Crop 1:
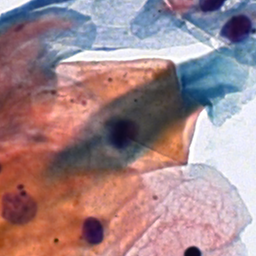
Papanicolaou-stained cervical smear at high power.
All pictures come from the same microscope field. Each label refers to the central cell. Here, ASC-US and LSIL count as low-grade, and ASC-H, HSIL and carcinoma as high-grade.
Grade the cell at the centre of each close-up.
Negative for intraepithelial lesion or malignancy (NILM).
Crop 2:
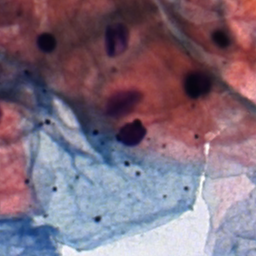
Negative for intraepithelial lesion or malignancy (NILM).
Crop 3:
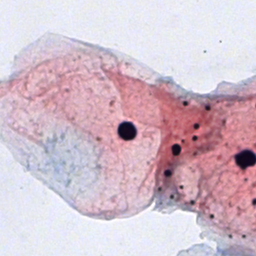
Classified as negative for intraepithelial lesion or malignancy (NILM).
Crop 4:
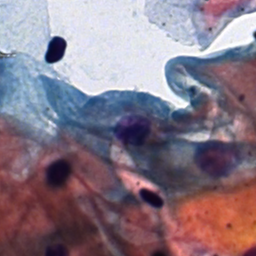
Classified as negative for intraepithelial lesion or malignancy (NILM).
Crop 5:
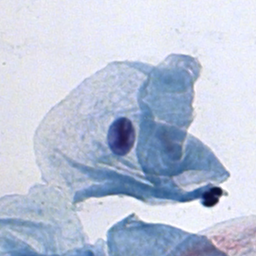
Interpretation: negative for intraepithelial lesion or malignancy (NILM).
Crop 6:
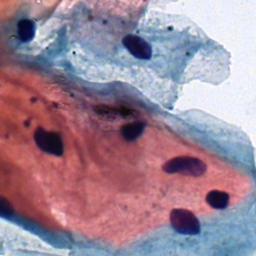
Read as negative for intraepithelial lesion or malignancy (NILM).